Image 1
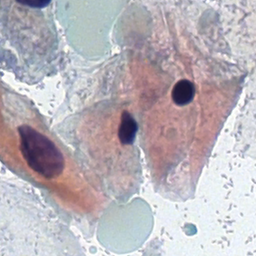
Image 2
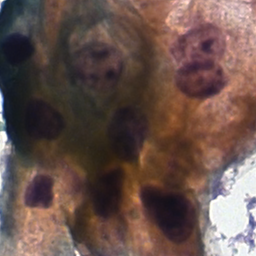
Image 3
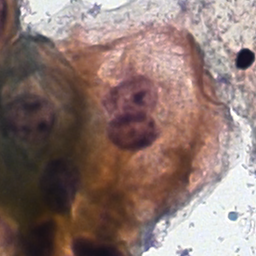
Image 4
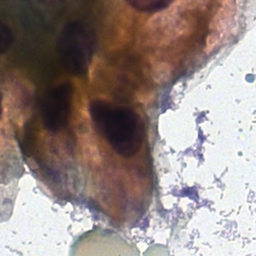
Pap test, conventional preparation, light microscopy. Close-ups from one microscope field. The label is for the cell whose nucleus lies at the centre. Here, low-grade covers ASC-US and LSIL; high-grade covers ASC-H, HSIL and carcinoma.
Image 1: negative for intraepithelial lesion or malignancy (NILM)
Image 2: atypical or low-grade squamous change (ASC-US or LSIL)
Image 3: atypical or low-grade squamous change (ASC-US or LSIL)
Image 4: atypical or low-grade squamous change (ASC-US or LSIL)